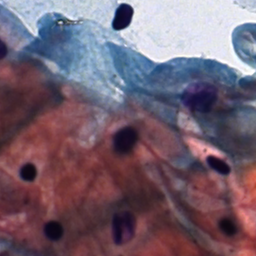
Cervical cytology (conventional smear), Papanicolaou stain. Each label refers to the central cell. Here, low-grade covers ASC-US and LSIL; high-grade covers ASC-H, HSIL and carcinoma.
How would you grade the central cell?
Read as negative for intraepithelial lesion or malignancy (NILM).